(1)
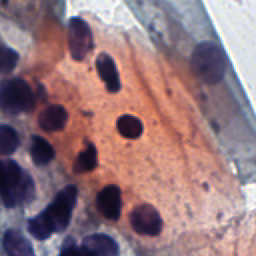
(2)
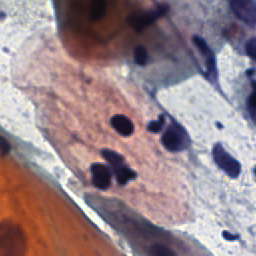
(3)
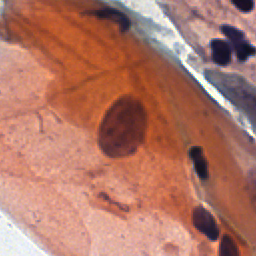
Conventional Pap smear, Papanicolaou stain, 40x objective.
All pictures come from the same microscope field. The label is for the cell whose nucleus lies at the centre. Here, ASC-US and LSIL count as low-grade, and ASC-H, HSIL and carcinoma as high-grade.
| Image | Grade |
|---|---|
| 1 | NILM |
| 2 | NILM |
| 3 | low-grade (ASC-US or LSIL) |